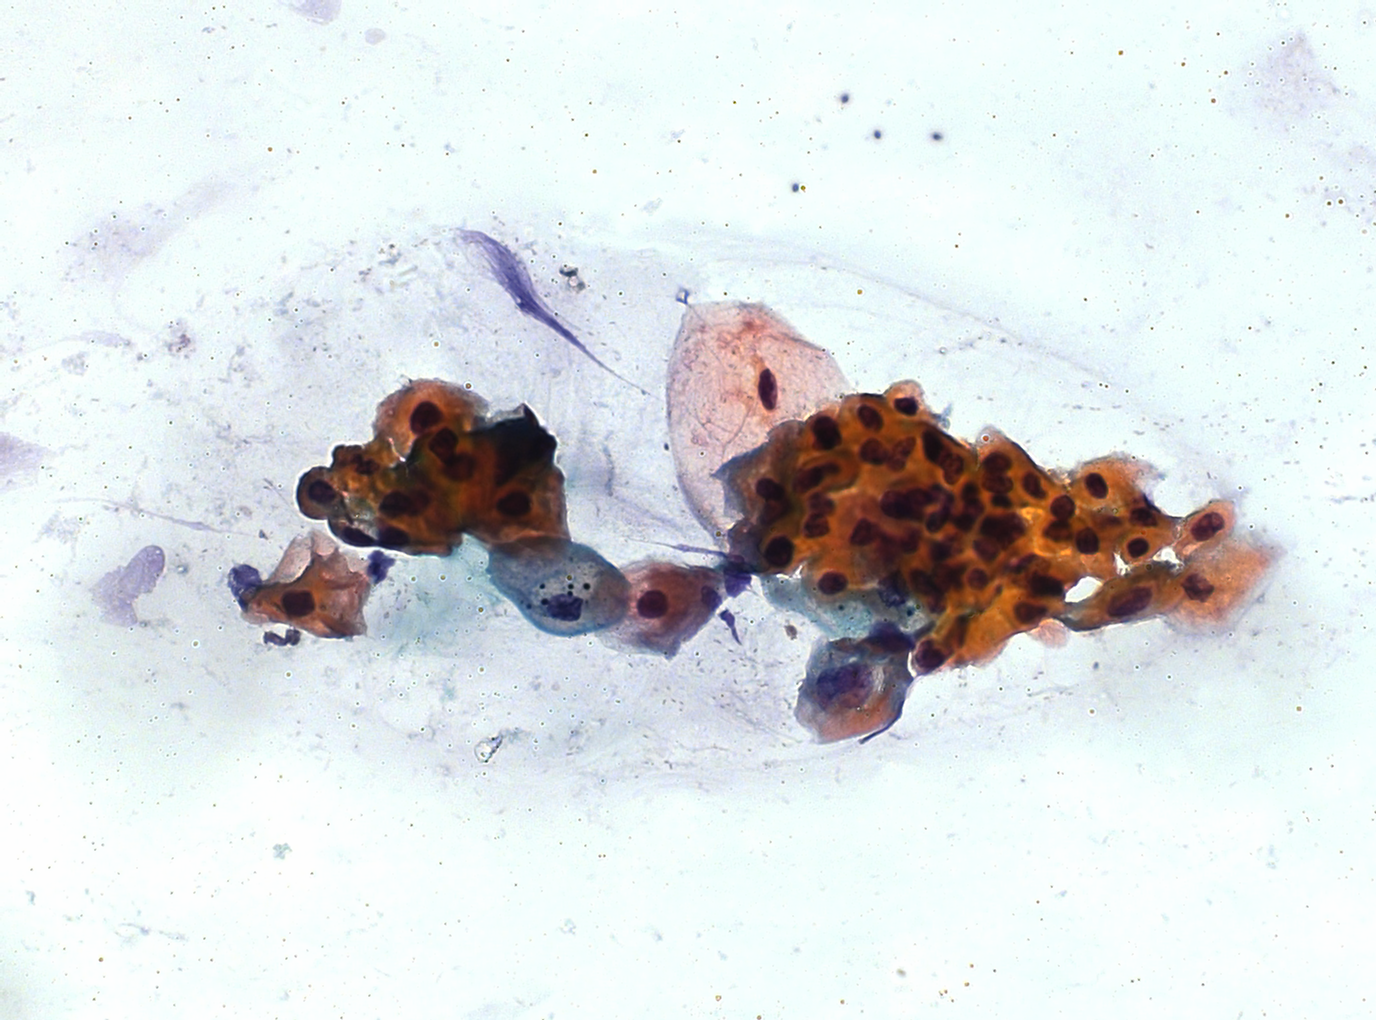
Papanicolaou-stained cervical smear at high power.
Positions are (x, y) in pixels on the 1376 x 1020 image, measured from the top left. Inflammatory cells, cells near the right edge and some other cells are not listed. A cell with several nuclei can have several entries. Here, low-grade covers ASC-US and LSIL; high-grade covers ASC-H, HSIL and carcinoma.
1. Low-grade: (768, 386)
2. Low-grade: (908, 405)
3. Low-grade: (433, 412)
4. Low-grade: (872, 413)
5. Low-grade: (827, 427)
6. Low-grade: (443, 437)
7. Low-grade: (903, 448)
8. Low-grade: (872, 451)
9. Low-grade: (997, 457)
10. Low-grade: (463, 466)
11. Low-grade: (809, 472)
12. Low-grade: (1102, 477)
13. Low-grade: (1003, 481)
14. Low-grade: (767, 487)
15. Low-grade: (323, 488)
16. Low-grade: (419, 498)
17. Low-grade: (898, 500)
18. Low-grade: (924, 500)
19. Low-grade: (395, 501)
20. Low-grade: (1070, 502)
21. Low-grade: (515, 503)
22. Low-grade: (823, 503)
23. Low-grade: (934, 520)
24. Low-grade: (1210, 522)
25. Low-grade: (864, 528)
26. Low-grade: (818, 531)
27. Low-grade: (352, 535)
28. Low-grade: (397, 535)
29. Low-grade: (1139, 541)
30. Low-grade: (1093, 542)
31. Low-grade: (780, 547)
32. Low-grade: (1035, 563)
33. Low-grade: (949, 580)
34. Low-grade: (922, 583)
35. Low-grade: (894, 585)
36. Low-grade: (1205, 590)
37. Low-grade: (653, 598)
38. Low-grade: (1134, 600)
39. Low-grade: (297, 605)
40. Low-grade: (565, 606)
41. Low-grade: (1027, 611)
42. Low-grade: (935, 655)
43. Low-grade: (853, 676)
44. Low-grade: (829, 687)
Listed nuclei by grade: 44 low-grade.
Highest grade among these cells: atypical or low-grade squamous change (ASC-US or LSIL).